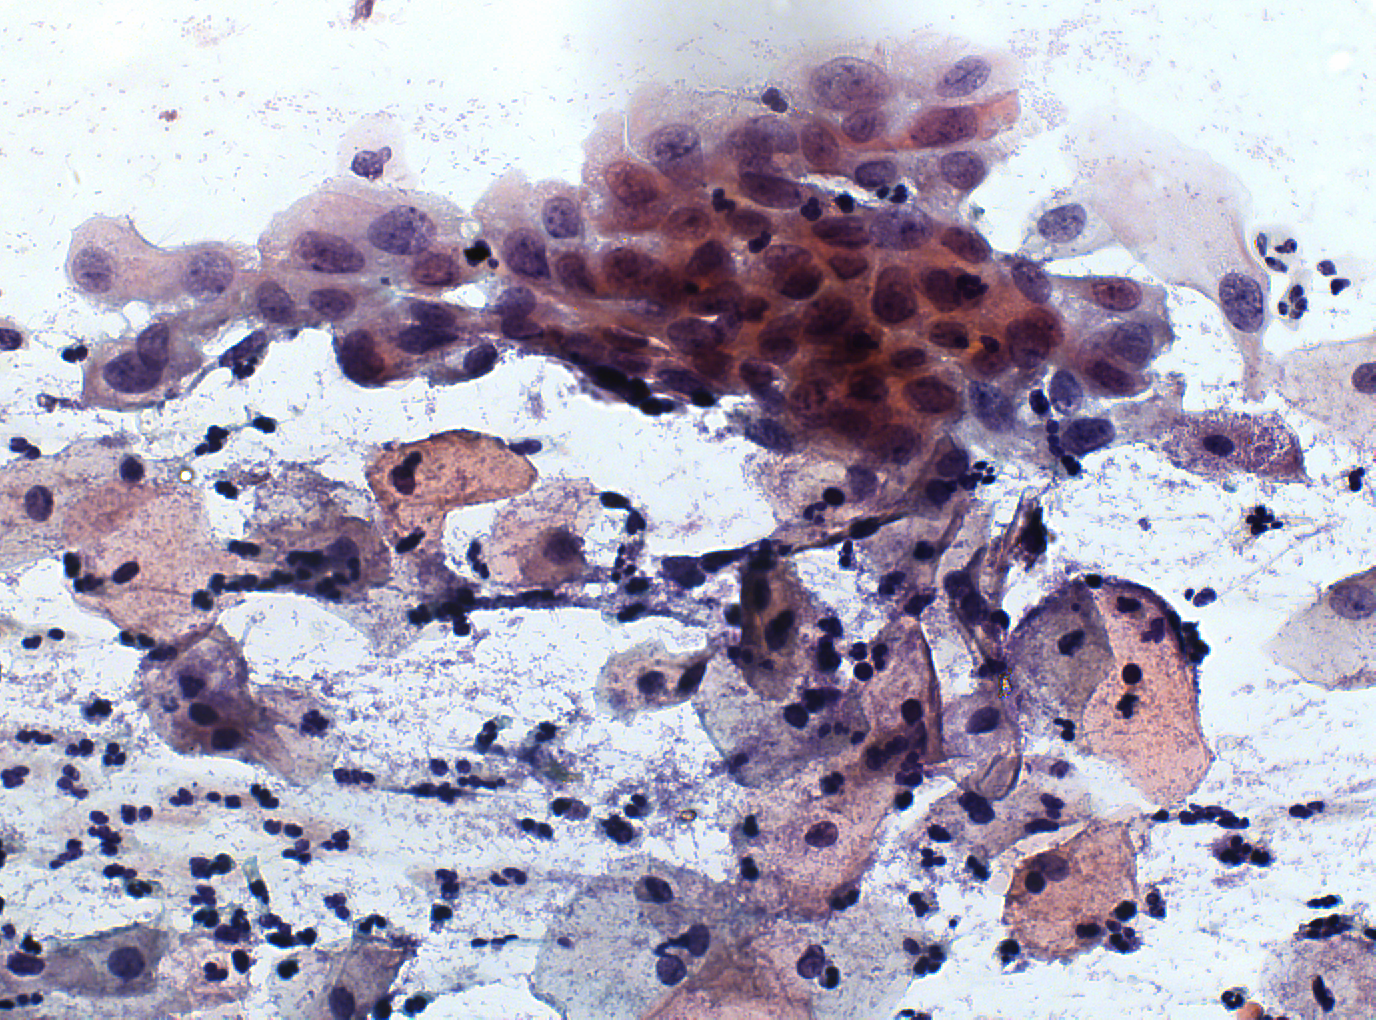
Conventional Pap smear, Papanicolaou stain, 40x objective.
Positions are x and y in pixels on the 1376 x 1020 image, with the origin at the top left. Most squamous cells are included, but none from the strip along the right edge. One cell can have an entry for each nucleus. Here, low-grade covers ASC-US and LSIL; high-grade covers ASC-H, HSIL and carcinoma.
High-grade range, ASC-H to squamous cell carcinoma: x=960, y=69; x=843, y=84; x=959, y=119; x=938, y=124; x=862, y=125; x=670, y=133; x=764, y=137; x=740, y=148; x=824, y=148; x=967, y=165; x=624, y=184; x=769, y=190; x=654, y=204; x=560, y=216; x=688, y=217; x=758, y=220; x=1068, y=220; x=898, y=227; x=844, y=228; x=977, y=243; x=788, y=248; x=529, y=250; x=97, y=267; x=624, y=272; x=572, y=273; x=203, y=276; x=667, y=281; x=794, y=283; x=1027, y=285; x=1117, y=293; x=720, y=295; x=517, y=300; x=283, y=301; x=637, y=301; x=329, y=302; x=899, y=302; x=438, y=317; x=828, y=320; x=700, y=321; x=733, y=322; x=525, y=330; x=948, y=338; x=1135, y=340; x=633, y=341; x=583, y=342; x=419, y=345; x=779, y=346; x=1033, y=347; x=167, y=350; x=352, y=350; x=982, y=352; x=248, y=355; x=909, y=355; x=475, y=356; x=629, y=356; x=712, y=361; x=138, y=362; x=832, y=362; x=765, y=368; x=1107, y=372; x=687, y=376; x=863, y=383; x=930, y=392; x=772, y=397; x=1067, y=400; x=797, y=402; x=995, y=414; x=847, y=416; x=765, y=425; x=1093, y=448; x=899, y=454; x=947, y=464
Low-grade (ASC-US or LSIL): x=412, y=230; x=327, y=254; x=1242, y=304
Negative (NILM): x=370, y=162; x=1228, y=445; x=404, y=474; x=834, y=497; x=43, y=498; x=565, y=540; x=345, y=547; x=122, y=569; x=975, y=611; x=1078, y=638; x=1133, y=668; x=649, y=675; x=902, y=708; x=798, y=712; x=198, y=714; x=978, y=715; x=224, y=738; x=819, y=835; x=1042, y=866; x=654, y=891; x=688, y=949; x=130, y=957; x=667, y=961; x=812, y=969; x=342, y=1004
Listed nuclei by grade: 72 high-grade, 25 NILM and 3 low-grade.
Most severe finding listed: high-grade range, ASC-H to squamous cell carcinoma.